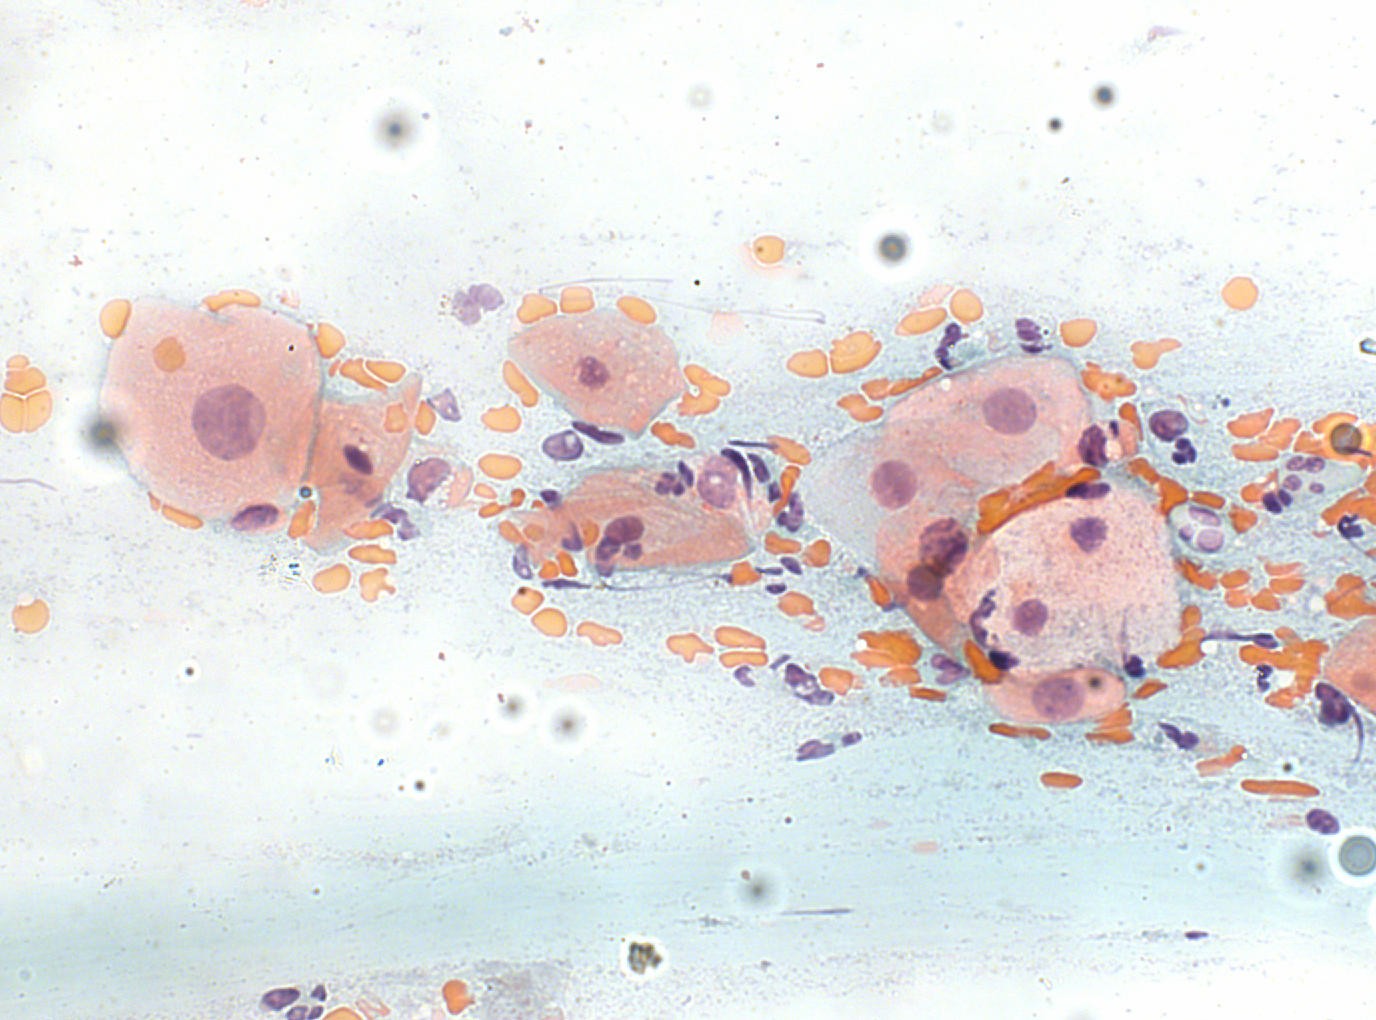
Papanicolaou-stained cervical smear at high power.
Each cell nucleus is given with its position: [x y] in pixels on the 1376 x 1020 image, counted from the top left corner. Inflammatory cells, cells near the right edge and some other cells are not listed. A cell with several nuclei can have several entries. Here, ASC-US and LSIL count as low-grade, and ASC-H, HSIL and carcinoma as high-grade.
1. NILM: [595 373]
2. Low-grade: [233 421]
3. NILM: [1004 423]
4. NILM: [360 463]
5. NILM: [712 482]
6. NILM: [904 490]
7. NILM: [622 520]
8. NILM: [1092 535]
9. NILM: [947 553]
10. NILM: [932 583]
11. NILM: [1039 610]
12. NILM: [1058 693]
Listed nuclei by grade: 11 NILM and 1 low-grade.
Most severe finding listed: low-grade (ASC-US or LSIL).